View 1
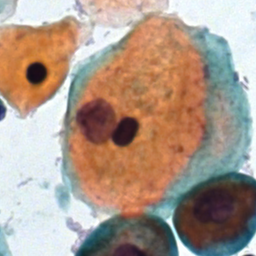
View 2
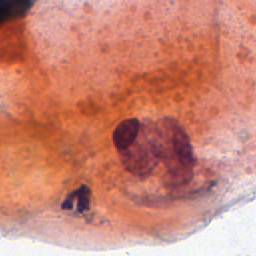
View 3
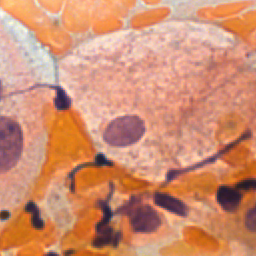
Cervical cytology (conventional smear), Papanicolaou stain.
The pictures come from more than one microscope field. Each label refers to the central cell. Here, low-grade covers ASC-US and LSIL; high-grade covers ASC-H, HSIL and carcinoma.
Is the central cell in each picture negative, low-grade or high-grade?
View 1: negative for intraepithelial lesion or malignancy (NILM)
View 2: negative for intraepithelial lesion or malignancy (NILM)
View 3: negative for intraepithelial lesion or malignancy (NILM)